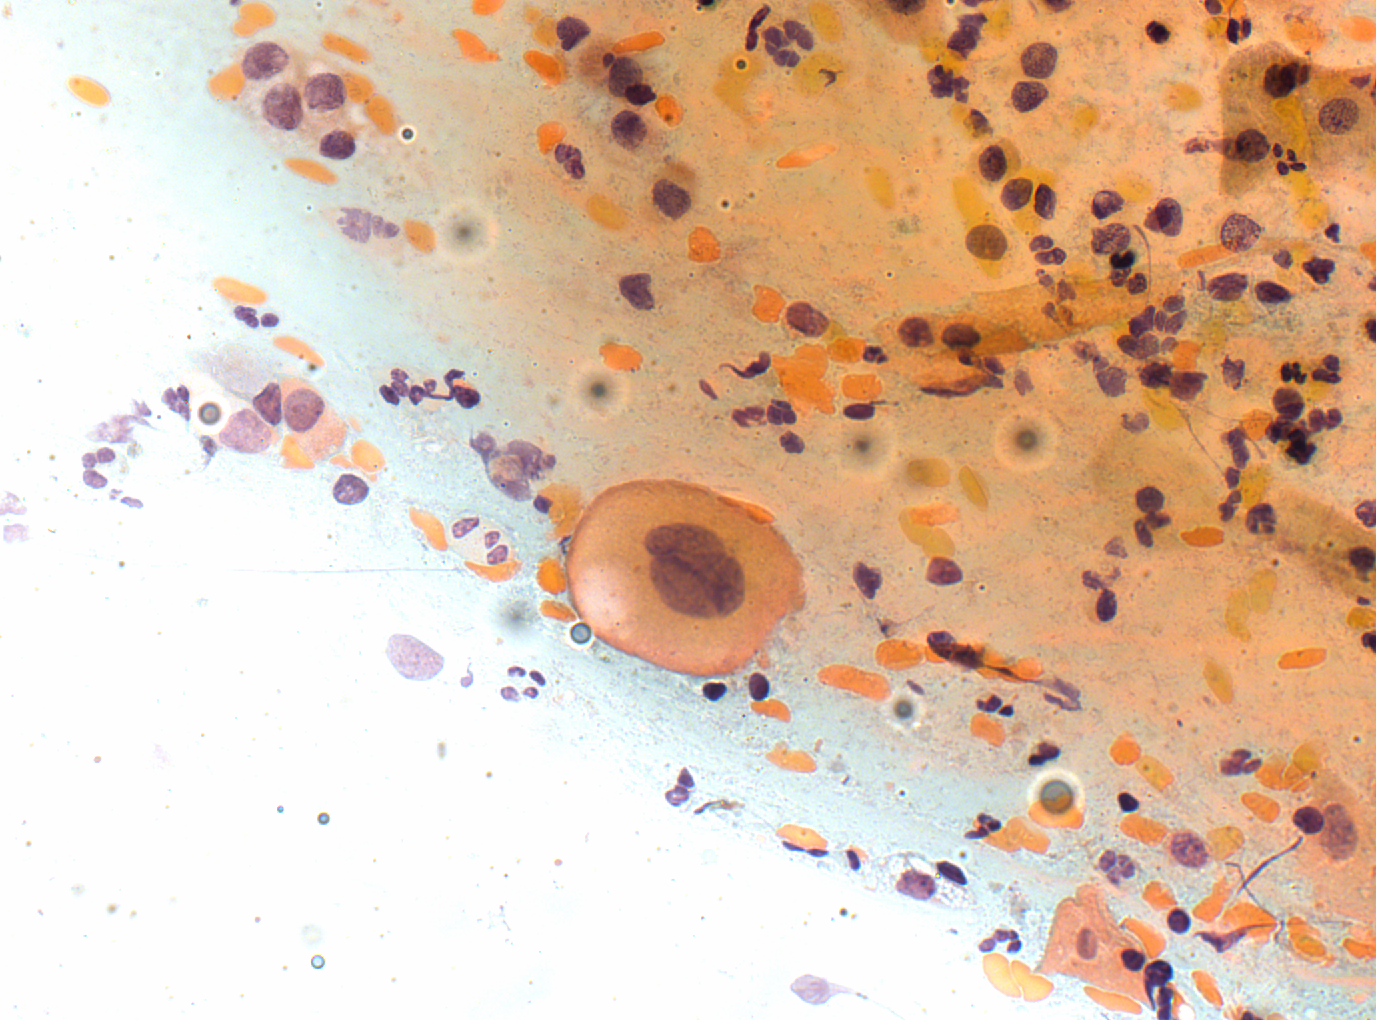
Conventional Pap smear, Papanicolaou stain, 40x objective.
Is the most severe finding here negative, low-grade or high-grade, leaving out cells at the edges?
Low-grade (ASC-US or LSIL).
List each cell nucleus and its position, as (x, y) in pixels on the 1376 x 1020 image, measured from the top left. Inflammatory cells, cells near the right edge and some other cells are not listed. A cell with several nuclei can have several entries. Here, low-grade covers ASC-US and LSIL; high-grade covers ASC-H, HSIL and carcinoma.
1. NILM: (277, 53)
2. NILM: (622, 80)
3. NILM: (334, 92)
4. NILM: (283, 108)
5. NILM: (630, 129)
6. NILM: (1253, 142)
7. NILM: (998, 159)
8. NILM: (1019, 189)
9. NILM: (662, 199)
10. NILM: (987, 239)
11. NILM: (812, 317)
12. NILM: (925, 330)
13. NILM: (963, 333)
14. NILM: (310, 393)
15. NILM: (272, 394)
16. NILM: (257, 433)
17. Low-grade: (687, 540)
18. Low-grade: (699, 580)
19. NILM: (1185, 855)
20. NILM: (1132, 962)